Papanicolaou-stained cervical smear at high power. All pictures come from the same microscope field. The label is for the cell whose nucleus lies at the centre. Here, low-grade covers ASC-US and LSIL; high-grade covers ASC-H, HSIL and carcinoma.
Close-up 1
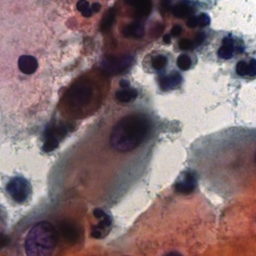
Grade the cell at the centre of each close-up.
Low-grade.
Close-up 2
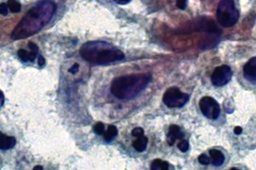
Classified as high-grade squamous abnormality (ASC-H, HSIL or carcinoma).